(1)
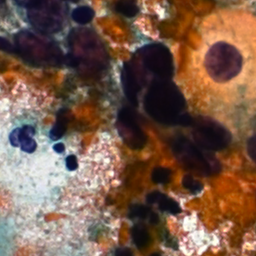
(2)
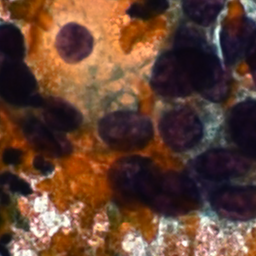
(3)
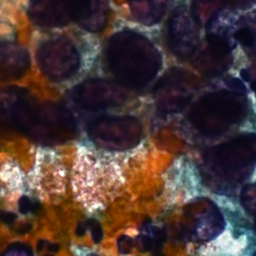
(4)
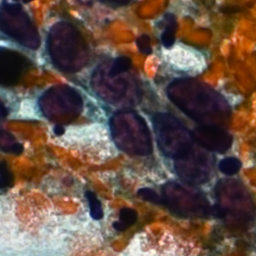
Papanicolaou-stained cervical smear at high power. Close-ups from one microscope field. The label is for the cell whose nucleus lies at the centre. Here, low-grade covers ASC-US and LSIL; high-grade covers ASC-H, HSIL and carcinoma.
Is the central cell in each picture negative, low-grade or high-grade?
Image 1: high-grade (ASC-H or worse)
Image 2: high-grade (ASC-H or worse)
Image 3: high-grade (ASC-H or worse)
Image 4: high-grade (ASC-H or worse)